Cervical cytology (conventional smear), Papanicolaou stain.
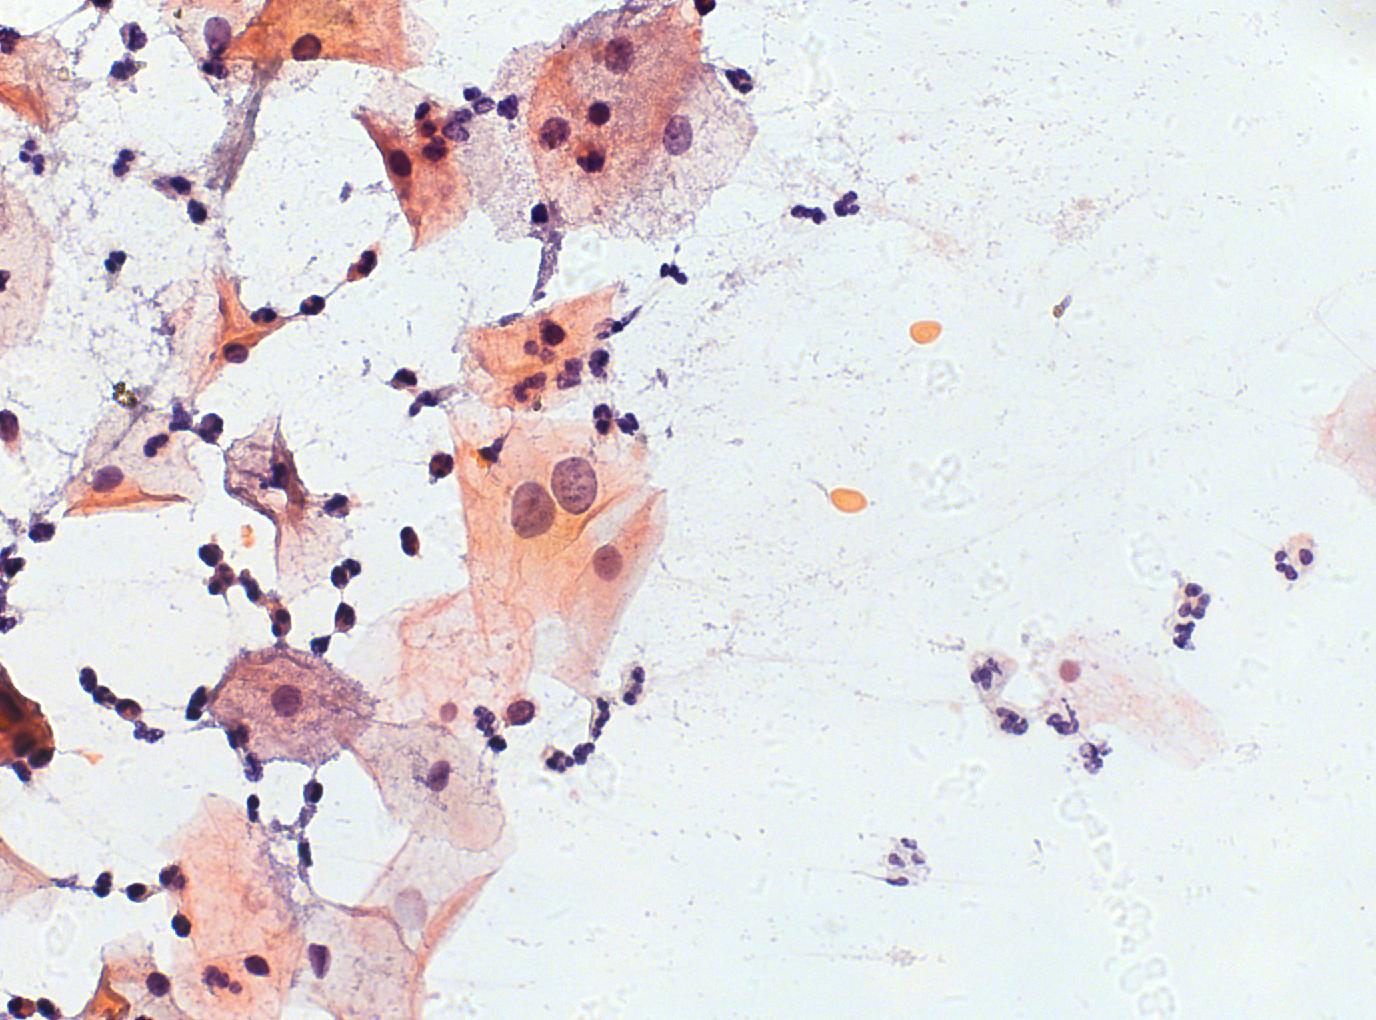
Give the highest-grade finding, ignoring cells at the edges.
Low-grade range, ASC-US to LSIL.
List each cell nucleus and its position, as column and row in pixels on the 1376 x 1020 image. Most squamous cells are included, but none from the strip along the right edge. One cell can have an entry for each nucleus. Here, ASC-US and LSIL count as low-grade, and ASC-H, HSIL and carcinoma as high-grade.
Low-grade range, ASC-US to LSIL: column 573, row 481; column 530, row 511
Negative (NILM): column 215, row 32; column 312, row 50; column 618, row 55; column 600, row 112; column 551, row 127; column 677, row 133; column 437, row 149; column 405, row 163; column 113, row 487; column 602, row 562; column 291, row 701; column 437, row 778; column 323, row 950; column 256, row 963; column 156, row 982
Listed nuclei by grade: 15 NILM and 2 low-grade.